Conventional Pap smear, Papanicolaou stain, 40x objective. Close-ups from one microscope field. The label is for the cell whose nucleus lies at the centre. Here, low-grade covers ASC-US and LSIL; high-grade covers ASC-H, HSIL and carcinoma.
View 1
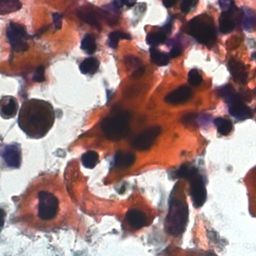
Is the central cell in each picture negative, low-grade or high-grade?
Seen here: atypical or low-grade squamous change (ASC-US or LSIL).
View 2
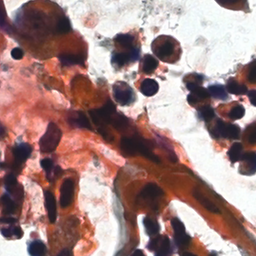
Classified as high-grade squamous abnormality (ASC-H, HSIL or carcinoma).
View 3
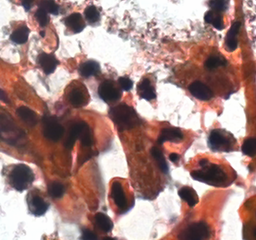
Interpretation: high-grade squamous abnormality (ASC-H, HSIL or carcinoma).
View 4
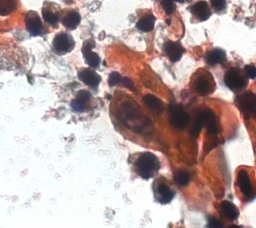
Classified as high-grade squamous abnormality (ASC-H, HSIL or carcinoma).
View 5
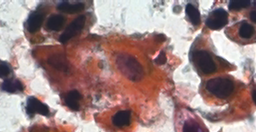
Interpretation: negative for intraepithelial lesion or malignancy (NILM).